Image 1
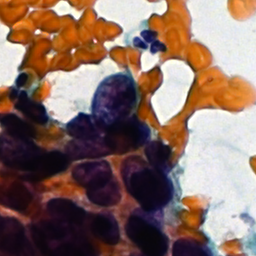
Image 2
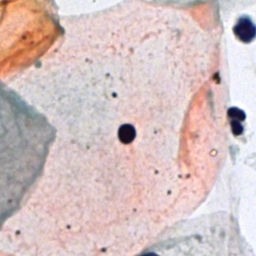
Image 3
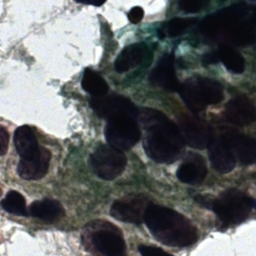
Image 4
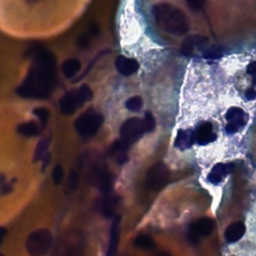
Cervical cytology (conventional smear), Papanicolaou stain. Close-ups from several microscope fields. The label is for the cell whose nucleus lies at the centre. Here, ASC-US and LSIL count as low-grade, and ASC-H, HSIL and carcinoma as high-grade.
Image 1: high-grade range, ASC-H to squamous cell carcinoma
Image 2: negative for intraepithelial lesion or malignancy (NILM)
Image 3: high-grade range, ASC-H to squamous cell carcinoma
Image 4: negative for intraepithelial lesion or malignancy (NILM)